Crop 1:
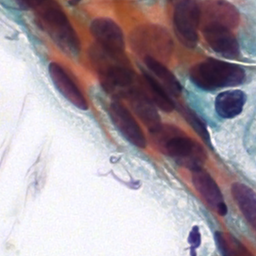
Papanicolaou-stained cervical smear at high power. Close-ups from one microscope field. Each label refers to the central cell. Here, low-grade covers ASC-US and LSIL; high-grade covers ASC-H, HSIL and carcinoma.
Grade: high-grade squamous abnormality (ASC-H, HSIL or carcinoma)
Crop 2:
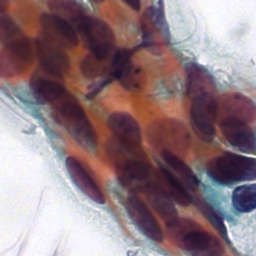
Grade: high-grade squamous abnormality (ASC-H, HSIL or carcinoma)
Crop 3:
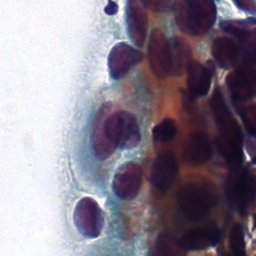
Grade: high-grade squamous abnormality (ASC-H, HSIL or carcinoma)
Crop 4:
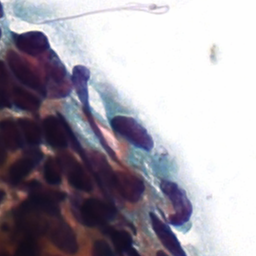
Grade: high-grade squamous abnormality (ASC-H, HSIL or carcinoma)
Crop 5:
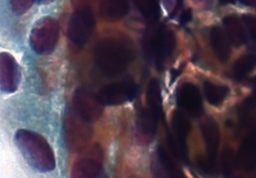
Grade: high-grade squamous abnormality (ASC-H, HSIL or carcinoma)